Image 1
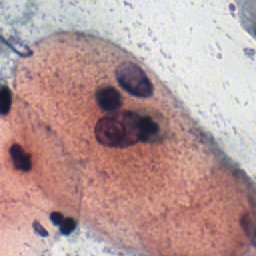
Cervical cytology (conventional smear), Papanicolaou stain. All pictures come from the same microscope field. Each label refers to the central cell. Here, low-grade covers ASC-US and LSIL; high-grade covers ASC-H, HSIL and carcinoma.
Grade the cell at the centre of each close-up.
Read as NILM.
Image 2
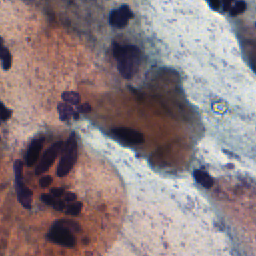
Interpretation: NILM.
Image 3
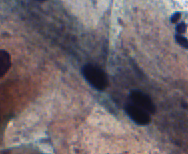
Classified as NILM.
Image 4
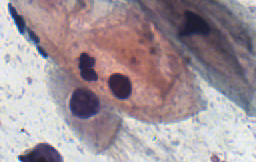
Seen here: NILM.
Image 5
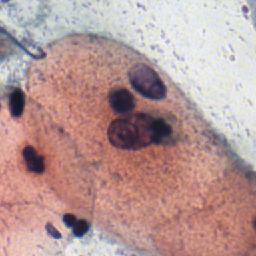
NILM.
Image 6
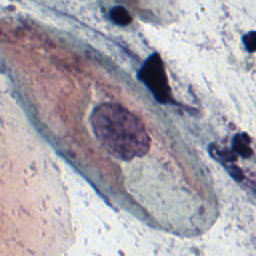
Classified as atypical or low-grade squamous change (ASC-US or LSIL).